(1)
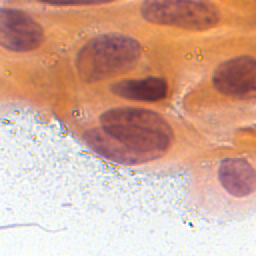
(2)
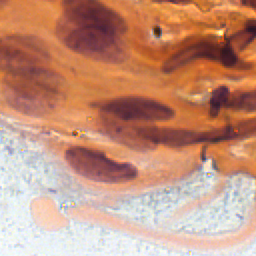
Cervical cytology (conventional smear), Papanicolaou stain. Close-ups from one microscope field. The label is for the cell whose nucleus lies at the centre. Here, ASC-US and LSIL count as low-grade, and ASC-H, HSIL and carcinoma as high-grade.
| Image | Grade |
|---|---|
| 1 | atypical or low-grade squamous change (ASC-US or LSIL) |
| 2 | atypical or low-grade squamous change (ASC-US or LSIL) |